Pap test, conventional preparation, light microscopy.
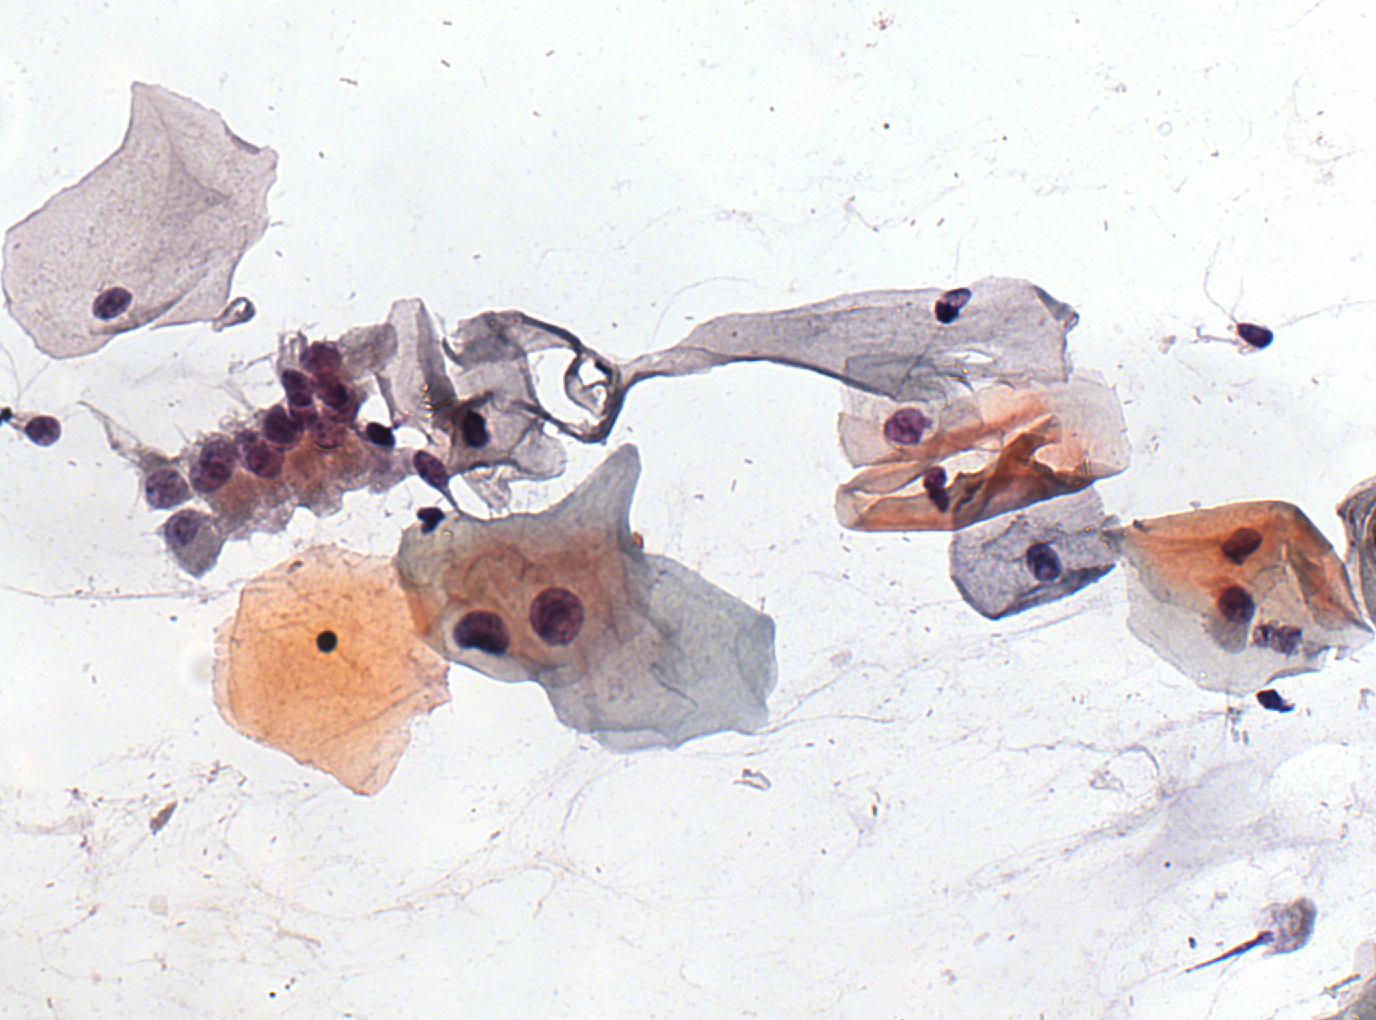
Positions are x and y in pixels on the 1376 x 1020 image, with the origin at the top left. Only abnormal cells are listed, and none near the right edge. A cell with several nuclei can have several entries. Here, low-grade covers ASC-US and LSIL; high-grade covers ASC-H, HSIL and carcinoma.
- x=909, y=424: low-grade range, ASC-US to LSIL
- x=938, y=485: low-grade range, ASC-US to LSIL
- x=563, y=612: low-grade range, ASC-US to LSIL
- x=483, y=631: low-grade range, ASC-US to LSIL
Most severe finding listed: atypical or low-grade squamous change (ASC-US or LSIL).